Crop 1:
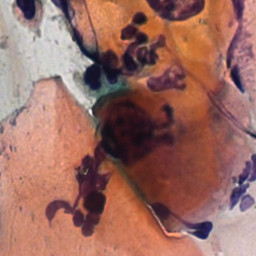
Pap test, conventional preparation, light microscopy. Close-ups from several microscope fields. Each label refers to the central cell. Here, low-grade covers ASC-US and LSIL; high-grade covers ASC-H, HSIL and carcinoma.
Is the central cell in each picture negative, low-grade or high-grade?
Atypical or low-grade squamous change (ASC-US or LSIL).
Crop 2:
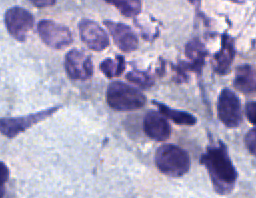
Read as negative (NILM).
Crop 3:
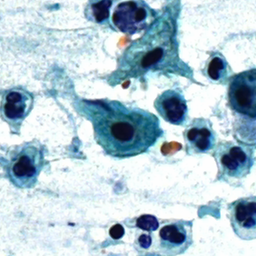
Classified as negative (NILM).